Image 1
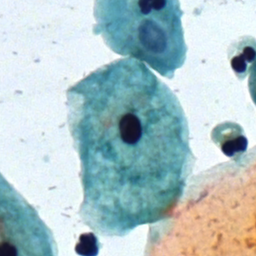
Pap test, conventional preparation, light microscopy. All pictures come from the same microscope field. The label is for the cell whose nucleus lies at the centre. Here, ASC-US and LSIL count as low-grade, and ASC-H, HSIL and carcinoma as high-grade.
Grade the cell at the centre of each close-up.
Interpretation: negative (NILM).
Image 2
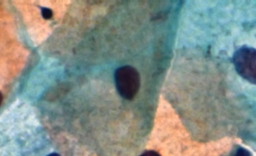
Classified as negative (NILM).
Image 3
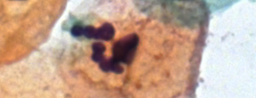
Classified as negative (NILM).
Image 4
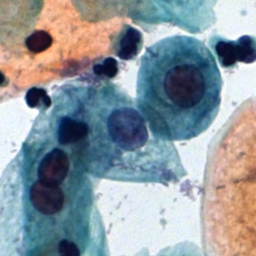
Negative (NILM).
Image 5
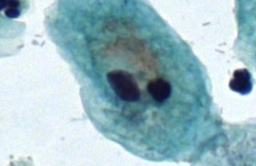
Classified as negative (NILM).